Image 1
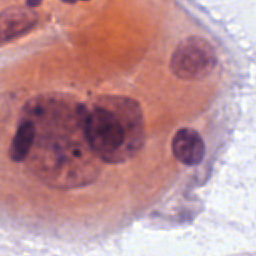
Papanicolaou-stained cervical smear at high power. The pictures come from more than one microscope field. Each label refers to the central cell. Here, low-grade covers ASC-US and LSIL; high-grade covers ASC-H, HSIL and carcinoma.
Seen here: low-grade (ASC-US or LSIL).
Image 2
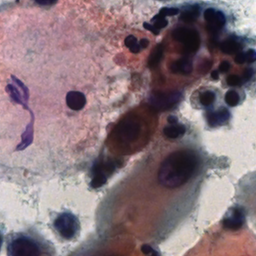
Interpretation: high-grade squamous abnormality (ASC-H, HSIL or carcinoma).